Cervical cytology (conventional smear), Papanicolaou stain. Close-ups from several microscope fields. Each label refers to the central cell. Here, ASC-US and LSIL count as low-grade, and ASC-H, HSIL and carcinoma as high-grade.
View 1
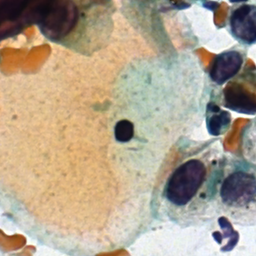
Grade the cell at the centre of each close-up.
Seen here: negative for intraepithelial lesion or malignancy (NILM).
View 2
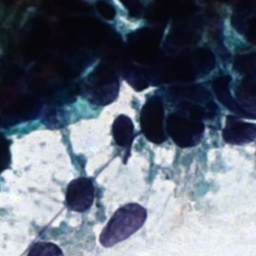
Interpretation: high-grade range, ASC-H to squamous cell carcinoma.
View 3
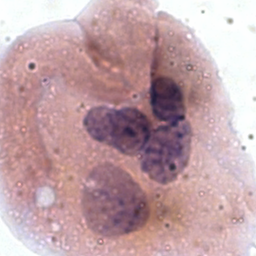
Interpretation: low-grade range, ASC-US to LSIL.
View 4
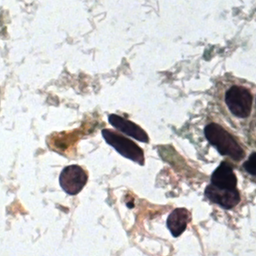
High-grade range, ASC-H to squamous cell carcinoma.
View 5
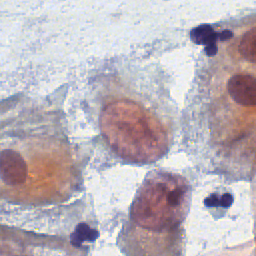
Interpretation: low-grade range, ASC-US to LSIL.